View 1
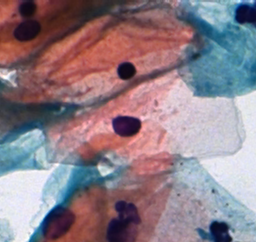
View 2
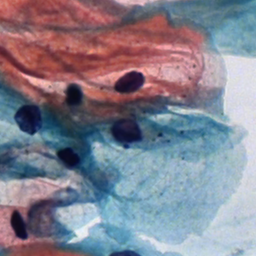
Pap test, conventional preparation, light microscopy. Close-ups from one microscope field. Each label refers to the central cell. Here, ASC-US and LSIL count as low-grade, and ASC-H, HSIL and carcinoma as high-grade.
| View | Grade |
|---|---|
| 1 | negative (NILM) |
| 2 | negative (NILM) |